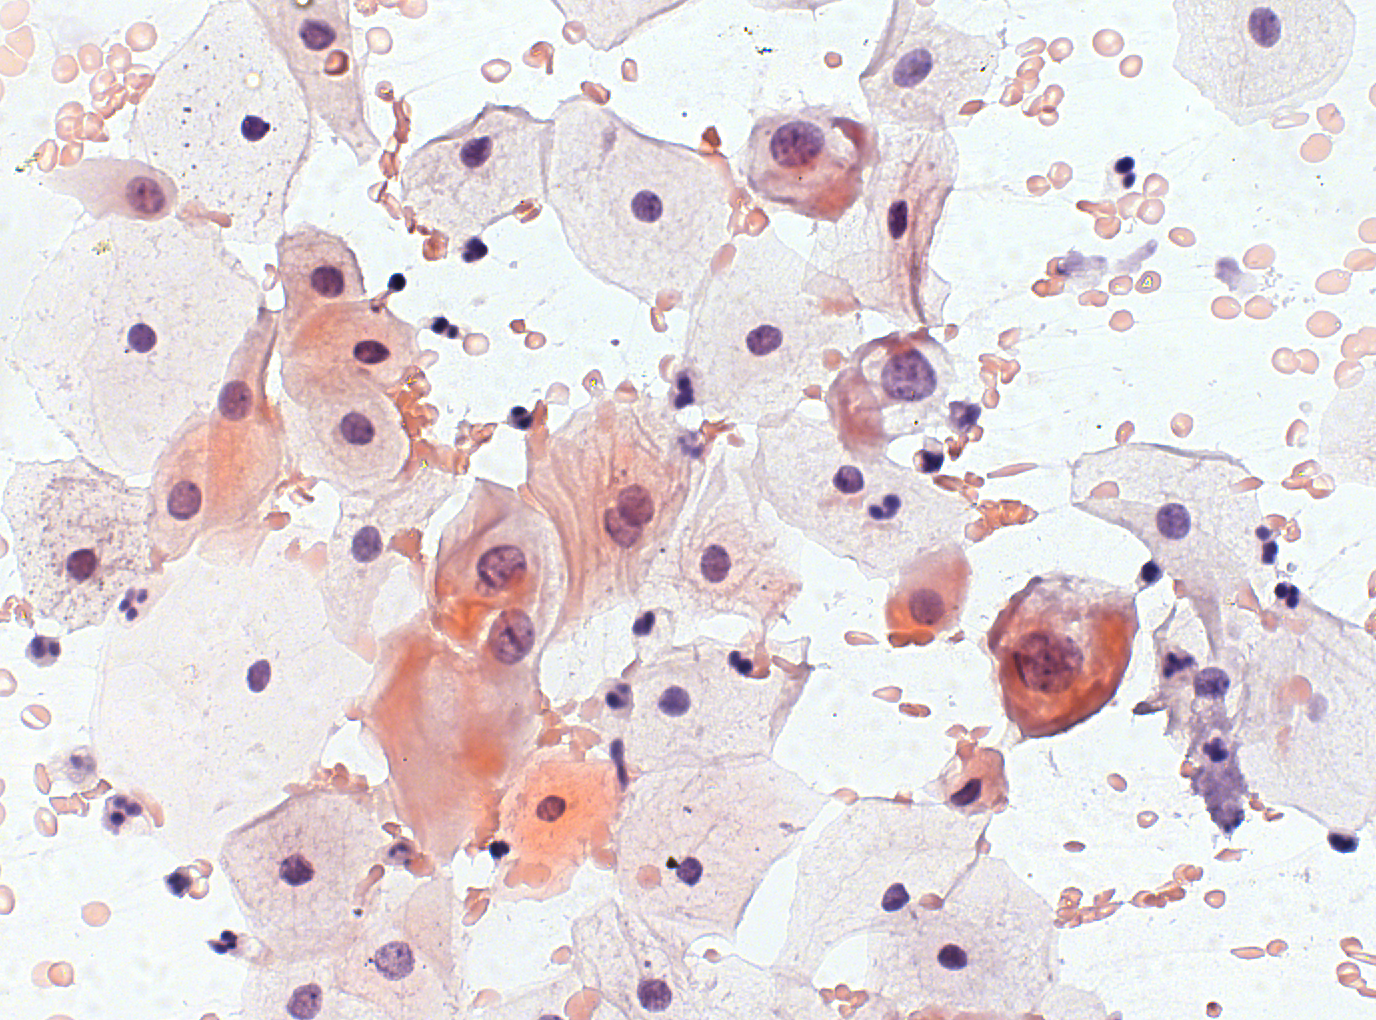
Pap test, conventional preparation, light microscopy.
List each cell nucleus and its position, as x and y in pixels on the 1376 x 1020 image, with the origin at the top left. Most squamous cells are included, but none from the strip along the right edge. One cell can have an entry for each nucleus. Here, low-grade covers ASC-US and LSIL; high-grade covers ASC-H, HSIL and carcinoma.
Low-grade range, ASC-US to LSIL: x=796, y=141; x=911, y=375; x=633, y=508; x=628, y=519; x=499, y=562; x=516, y=627; x=1049, y=662
Negative (NILM): x=1268, y=23; x=315, y=35; x=932, y=68; x=248, y=132; x=472, y=151; x=149, y=196; x=659, y=203; x=903, y=208; x=333, y=275; x=143, y=331; x=770, y=335; x=382, y=340; x=237, y=398; x=364, y=424; x=844, y=484; x=189, y=491; x=1182, y=514; x=371, y=534; x=100, y=547; x=703, y=567; x=930, y=604; x=259, y=674; x=673, y=698; x=962, y=793; x=552, y=807; x=302, y=864; x=690, y=870; x=892, y=899; x=950, y=956; x=403, y=972; x=655, y=999
Most severe finding listed: atypical or low-grade squamous change (ASC-US or LSIL).